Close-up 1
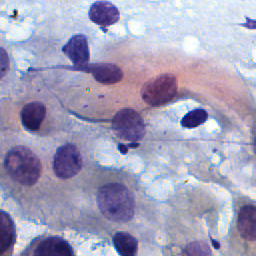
Papanicolaou-stained cervical smear at high power.
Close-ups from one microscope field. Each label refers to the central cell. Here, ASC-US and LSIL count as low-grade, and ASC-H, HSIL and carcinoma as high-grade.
Read as negative (NILM).
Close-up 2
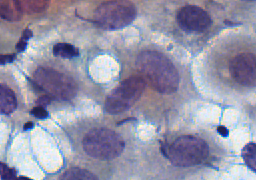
Negative (NILM).
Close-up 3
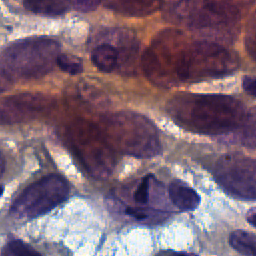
Read as high-grade range, ASC-H to squamous cell carcinoma.
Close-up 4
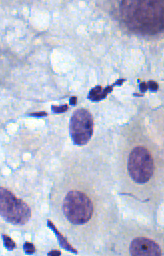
Interpretation: negative (NILM).
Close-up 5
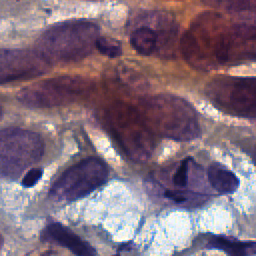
High-grade range, ASC-H to squamous cell carcinoma.